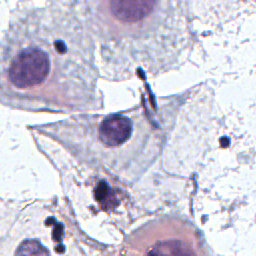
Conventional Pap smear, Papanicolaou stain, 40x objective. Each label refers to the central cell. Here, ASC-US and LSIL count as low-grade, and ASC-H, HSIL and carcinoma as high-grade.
{"grade": "NILM"}